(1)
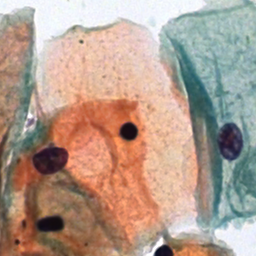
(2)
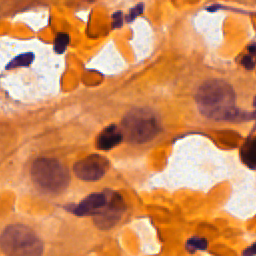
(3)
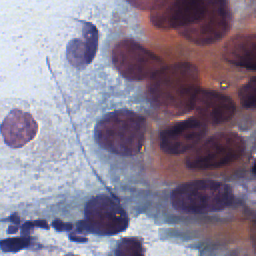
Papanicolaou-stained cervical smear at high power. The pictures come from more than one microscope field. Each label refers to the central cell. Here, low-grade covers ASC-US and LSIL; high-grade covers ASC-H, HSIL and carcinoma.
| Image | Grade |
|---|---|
| 1 | negative (NILM) |
| 2 | negative (NILM) |
| 3 | high-grade (ASC-H or worse) |